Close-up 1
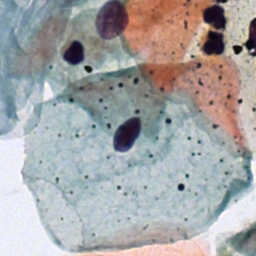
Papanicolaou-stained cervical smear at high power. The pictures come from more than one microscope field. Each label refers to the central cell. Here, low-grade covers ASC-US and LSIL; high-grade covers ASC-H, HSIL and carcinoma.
Negative for intraepithelial lesion or malignancy (NILM).
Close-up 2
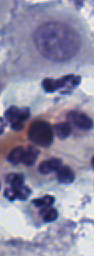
Seen here: negative for intraepithelial lesion or malignancy (NILM).
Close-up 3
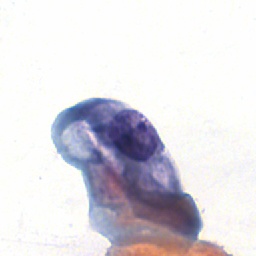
Interpretation: low-grade range, ASC-US to LSIL.
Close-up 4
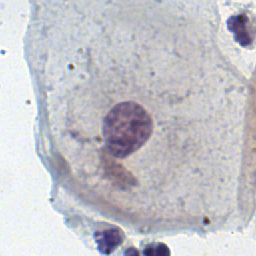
Interpretation: low-grade range, ASC-US to LSIL.
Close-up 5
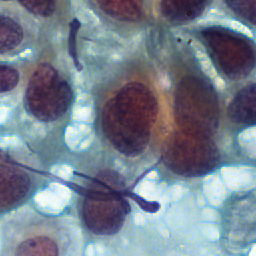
Classified as high-grade squamous abnormality (ASC-H, HSIL or carcinoma).
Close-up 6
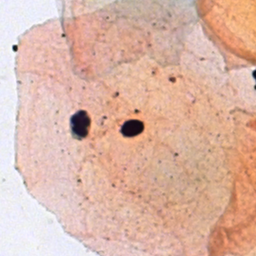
Interpretation: negative for intraepithelial lesion or malignancy (NILM).